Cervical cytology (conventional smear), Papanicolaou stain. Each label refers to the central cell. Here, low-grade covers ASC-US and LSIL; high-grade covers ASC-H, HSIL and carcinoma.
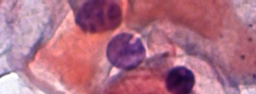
Classified as negative (NILM).